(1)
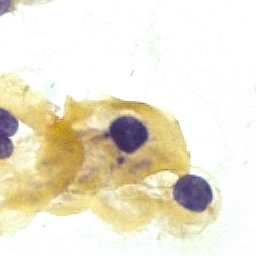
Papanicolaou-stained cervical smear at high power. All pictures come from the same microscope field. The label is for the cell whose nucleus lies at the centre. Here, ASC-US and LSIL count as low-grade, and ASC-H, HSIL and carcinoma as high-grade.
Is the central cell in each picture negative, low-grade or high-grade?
Read as atypical or low-grade squamous change (ASC-US or LSIL).
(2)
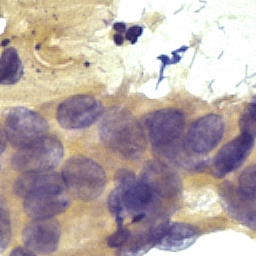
NILM.
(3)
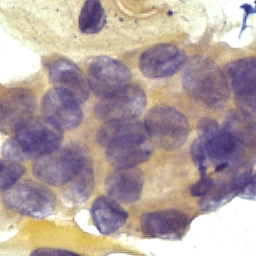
Interpretation: NILM.